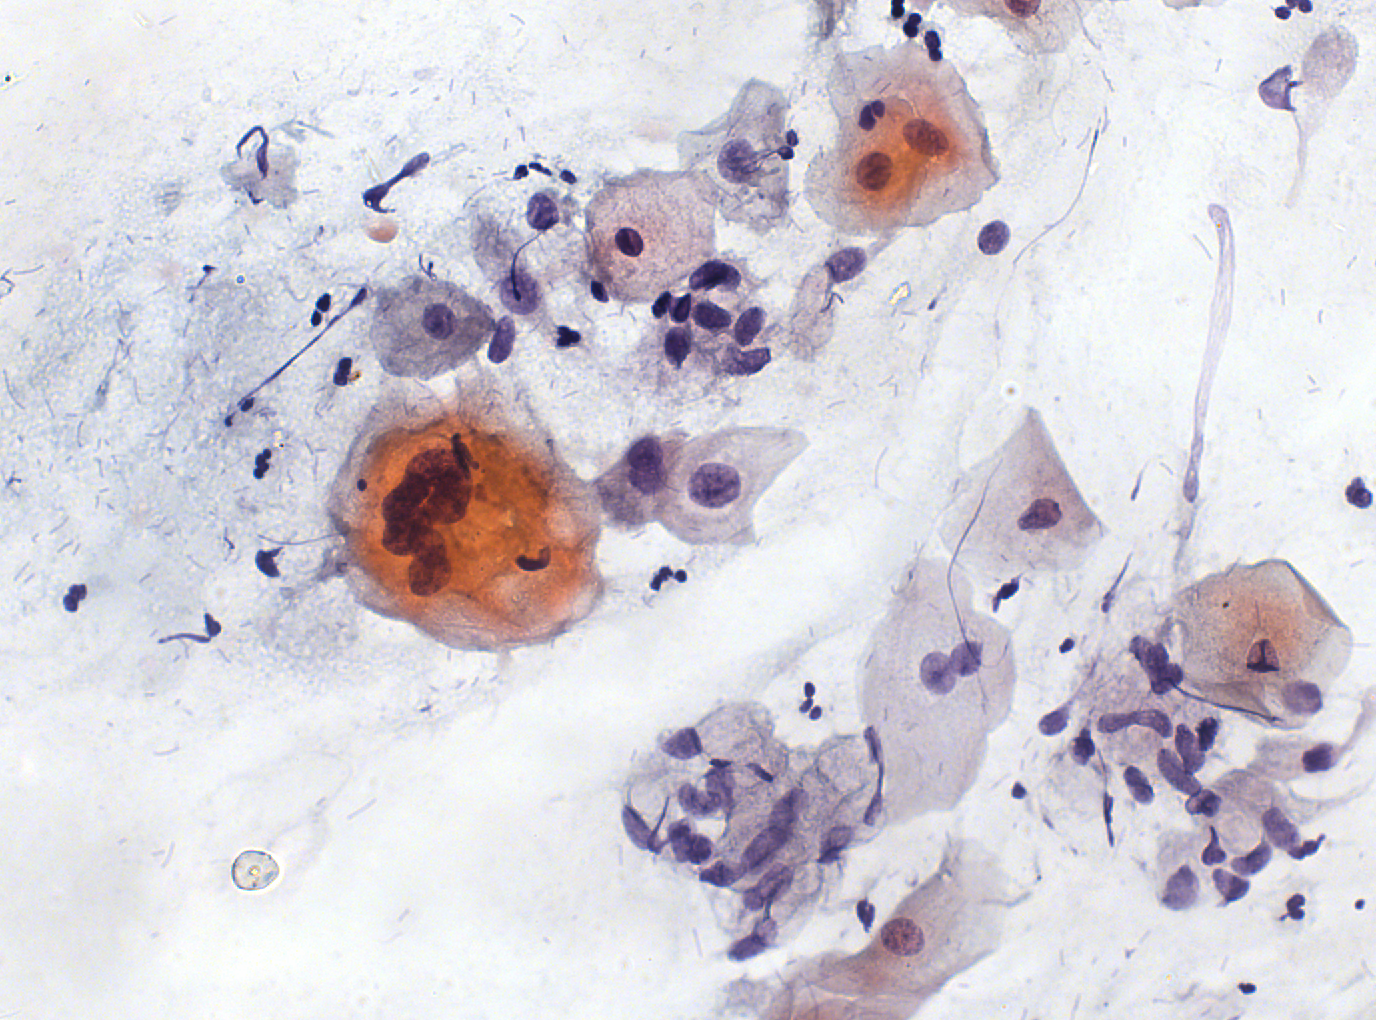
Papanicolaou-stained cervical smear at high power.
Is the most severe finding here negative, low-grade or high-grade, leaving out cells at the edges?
Low-grade (ASC-US or LSIL).
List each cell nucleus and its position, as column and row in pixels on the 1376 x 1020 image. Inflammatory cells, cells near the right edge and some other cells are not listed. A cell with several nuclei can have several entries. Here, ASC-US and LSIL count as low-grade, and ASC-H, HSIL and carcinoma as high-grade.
1. NILM: column 1027, row 1
2. NILM: column 925, row 139
3. NILM: column 734, row 163
4. NILM: column 877, row 179
5. NILM: column 553, row 204
6. NILM: column 634, row 240
7. NILM: column 850, row 263
8. NILM: column 710, row 274
9. NILM: column 529, row 285
10. NILM: column 715, row 312
11. NILM: column 430, row 318
12. NILM: column 753, row 323
13. NILM: column 680, row 342
14. NILM: column 752, row 362
15. NILM: column 647, row 454
16. NILM: column 654, row 475
17. Low-grade: column 448, row 481
18. NILM: column 715, row 484
19. Low-grade: column 409, row 487
20. NILM: column 1042, row 513
21. Low-grade: column 408, row 524
22. Low-grade: column 428, row 545
23. Low-grade: column 430, row 570
24. NILM: column 965, row 648
25. NILM: column 1148, row 648
26. NILM: column 1160, row 658
27. NILM: column 1263, row 658
28. NILM: column 1172, row 675
29. NILM: column 933, row 676
30. NILM: column 1095, row 720
31. NILM: column 1164, row 724
32. NILM: column 1059, row 725
33. NILM: column 675, row 744
34. NILM: column 1198, row 745
35. NILM: column 1097, row 747
36. NILM: column 1145, row 767
37. NILM: column 717, row 781
38. NILM: column 1183, row 785
39. NILM: column 692, row 790
40. NILM: column 782, row 810
41. NILM: column 634, row 826
42. NILM: column 835, row 836
43. NILM: column 682, row 840
44. NILM: column 778, row 847
45. NILM: column 695, row 849
46. NILM: column 1219, row 854
47. NILM: column 1252, row 860
48. NILM: column 715, row 872
49. NILM: column 1239, row 879
50. NILM: column 782, row 880
51. NILM: column 1185, row 888
52. NILM: column 753, row 895
53. NILM: column 752, row 939
54. NILM: column 902, row 940
Listed nuclei by grade: 49 NILM and 5 low-grade.